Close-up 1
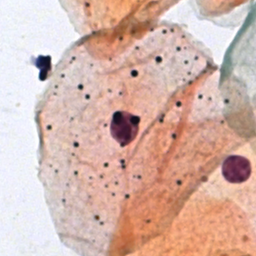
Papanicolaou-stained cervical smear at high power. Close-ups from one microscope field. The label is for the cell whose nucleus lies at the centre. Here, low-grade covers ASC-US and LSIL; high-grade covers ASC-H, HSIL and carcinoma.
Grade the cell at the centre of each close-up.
Seen here: NILM.
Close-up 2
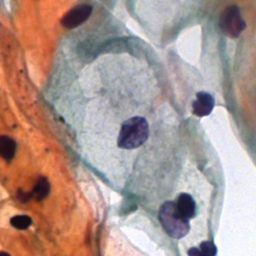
NILM.
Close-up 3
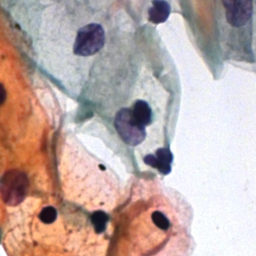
NILM.
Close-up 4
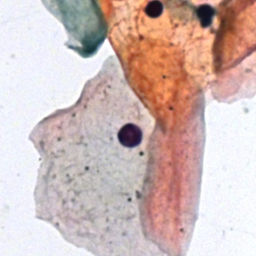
Read as NILM.